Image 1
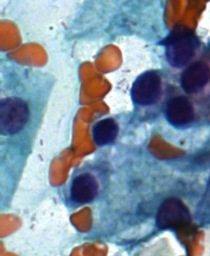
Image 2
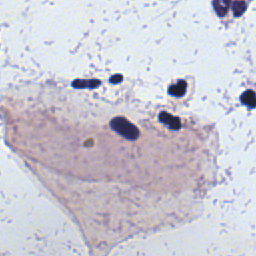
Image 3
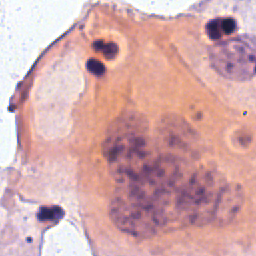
Conventional Pap smear, Papanicolaou stain, 40x objective.
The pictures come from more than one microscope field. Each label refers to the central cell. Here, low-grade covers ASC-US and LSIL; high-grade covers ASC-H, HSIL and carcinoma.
Image 1: negative (NILM)
Image 2: negative (NILM)
Image 3: low-grade range, ASC-US to LSIL